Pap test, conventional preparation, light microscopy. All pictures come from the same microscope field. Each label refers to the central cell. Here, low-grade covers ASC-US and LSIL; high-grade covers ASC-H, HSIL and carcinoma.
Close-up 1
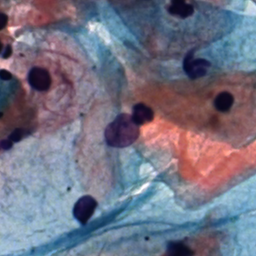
Read as negative for intraepithelial lesion or malignancy (NILM).
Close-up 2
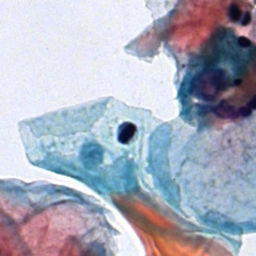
Interpretation: negative for intraepithelial lesion or malignancy (NILM).
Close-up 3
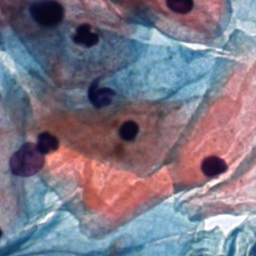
Negative for intraepithelial lesion or malignancy (NILM).
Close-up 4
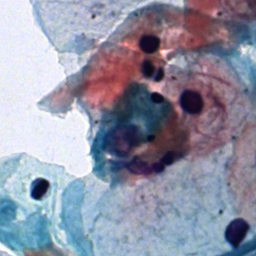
Negative for intraepithelial lesion or malignancy (NILM).
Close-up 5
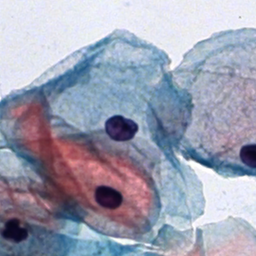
Classified as negative for intraepithelial lesion or malignancy (NILM).